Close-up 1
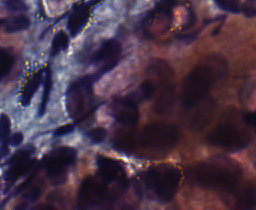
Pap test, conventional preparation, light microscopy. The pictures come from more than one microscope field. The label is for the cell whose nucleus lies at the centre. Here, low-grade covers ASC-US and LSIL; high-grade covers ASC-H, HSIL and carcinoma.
Grade: negative (NILM)
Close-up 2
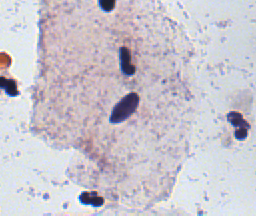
Grade: negative (NILM)
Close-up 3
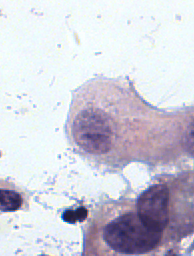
Grade: high-grade range, ASC-H to squamous cell carcinoma